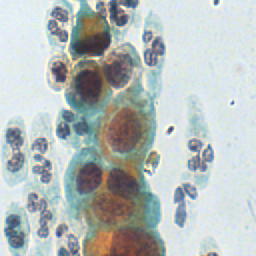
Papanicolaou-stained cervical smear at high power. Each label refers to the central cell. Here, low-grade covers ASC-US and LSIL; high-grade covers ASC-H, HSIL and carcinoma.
Seen here: high-grade squamous abnormality (ASC-H, HSIL or carcinoma).